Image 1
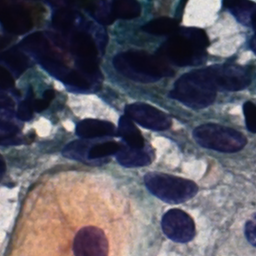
Cervical cytology (conventional smear), Papanicolaou stain.
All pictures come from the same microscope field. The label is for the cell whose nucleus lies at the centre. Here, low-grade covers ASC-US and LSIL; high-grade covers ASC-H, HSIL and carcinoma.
High-grade (ASC-H or worse).
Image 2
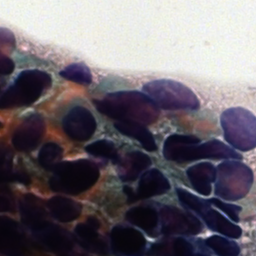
High-grade (ASC-H or worse).
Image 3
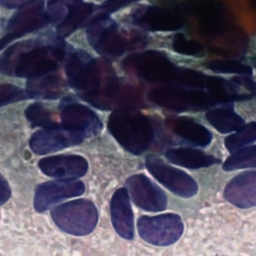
Read as high-grade (ASC-H or worse).
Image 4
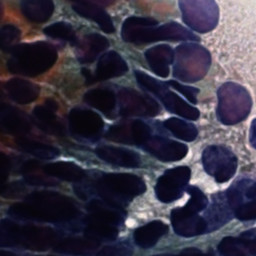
Interpretation: high-grade (ASC-H or worse).
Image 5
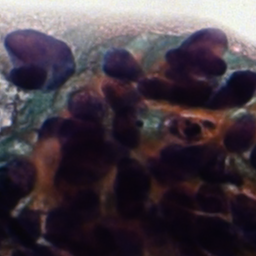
Interpretation: high-grade (ASC-H or worse).